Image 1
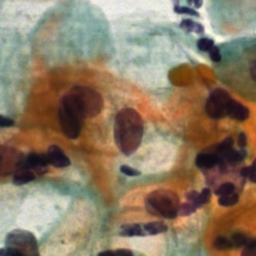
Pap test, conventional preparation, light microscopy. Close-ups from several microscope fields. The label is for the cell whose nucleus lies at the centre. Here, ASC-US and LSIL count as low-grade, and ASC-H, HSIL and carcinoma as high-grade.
Grade: negative for intraepithelial lesion or malignancy (NILM)
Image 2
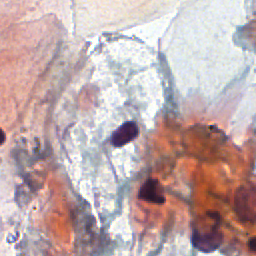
Grade: negative for intraepithelial lesion or malignancy (NILM)
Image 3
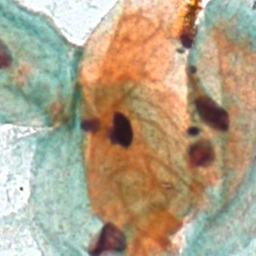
Grade: negative for intraepithelial lesion or malignancy (NILM)
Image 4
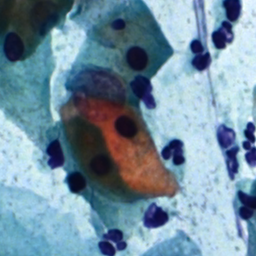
Grade: negative for intraepithelial lesion or malignancy (NILM)